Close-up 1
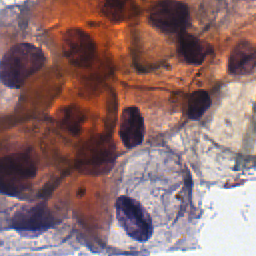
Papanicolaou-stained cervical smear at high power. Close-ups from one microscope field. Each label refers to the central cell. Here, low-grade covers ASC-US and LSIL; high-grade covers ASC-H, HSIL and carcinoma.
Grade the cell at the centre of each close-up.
Seen here: atypical or low-grade squamous change (ASC-US or LSIL).
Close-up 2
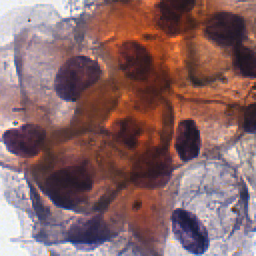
Seen here: atypical or low-grade squamous change (ASC-US or LSIL).
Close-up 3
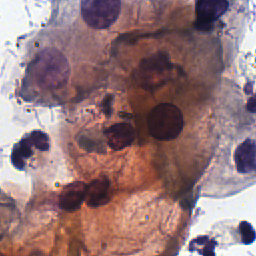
Atypical or low-grade squamous change (ASC-US or LSIL).
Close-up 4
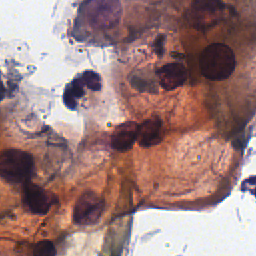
Interpretation: atypical or low-grade squamous change (ASC-US or LSIL).